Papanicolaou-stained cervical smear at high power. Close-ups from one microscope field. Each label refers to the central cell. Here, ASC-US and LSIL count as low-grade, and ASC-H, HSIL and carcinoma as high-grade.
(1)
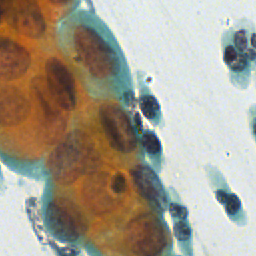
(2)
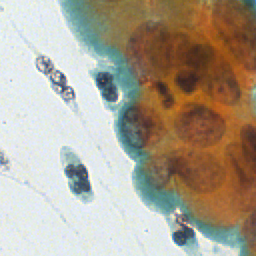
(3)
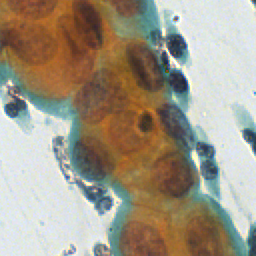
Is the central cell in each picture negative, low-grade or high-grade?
Image 1: negative for intraepithelial lesion or malignancy (NILM)
Image 2: negative for intraepithelial lesion or malignancy (NILM)
Image 3: negative for intraepithelial lesion or malignancy (NILM)